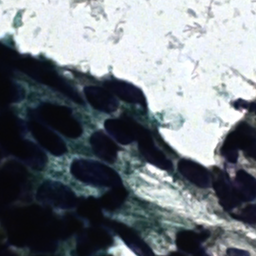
Conventional Pap smear, Papanicolaou stain, 40x objective.
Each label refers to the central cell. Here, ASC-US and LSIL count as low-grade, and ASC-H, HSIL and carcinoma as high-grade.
Classified as high-grade squamous abnormality (ASC-H, HSIL or carcinoma).